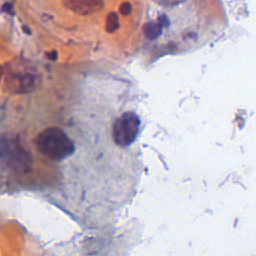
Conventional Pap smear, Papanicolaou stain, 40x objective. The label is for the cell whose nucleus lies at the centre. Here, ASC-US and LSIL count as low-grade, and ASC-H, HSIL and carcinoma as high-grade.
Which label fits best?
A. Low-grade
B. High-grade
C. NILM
C. NILM